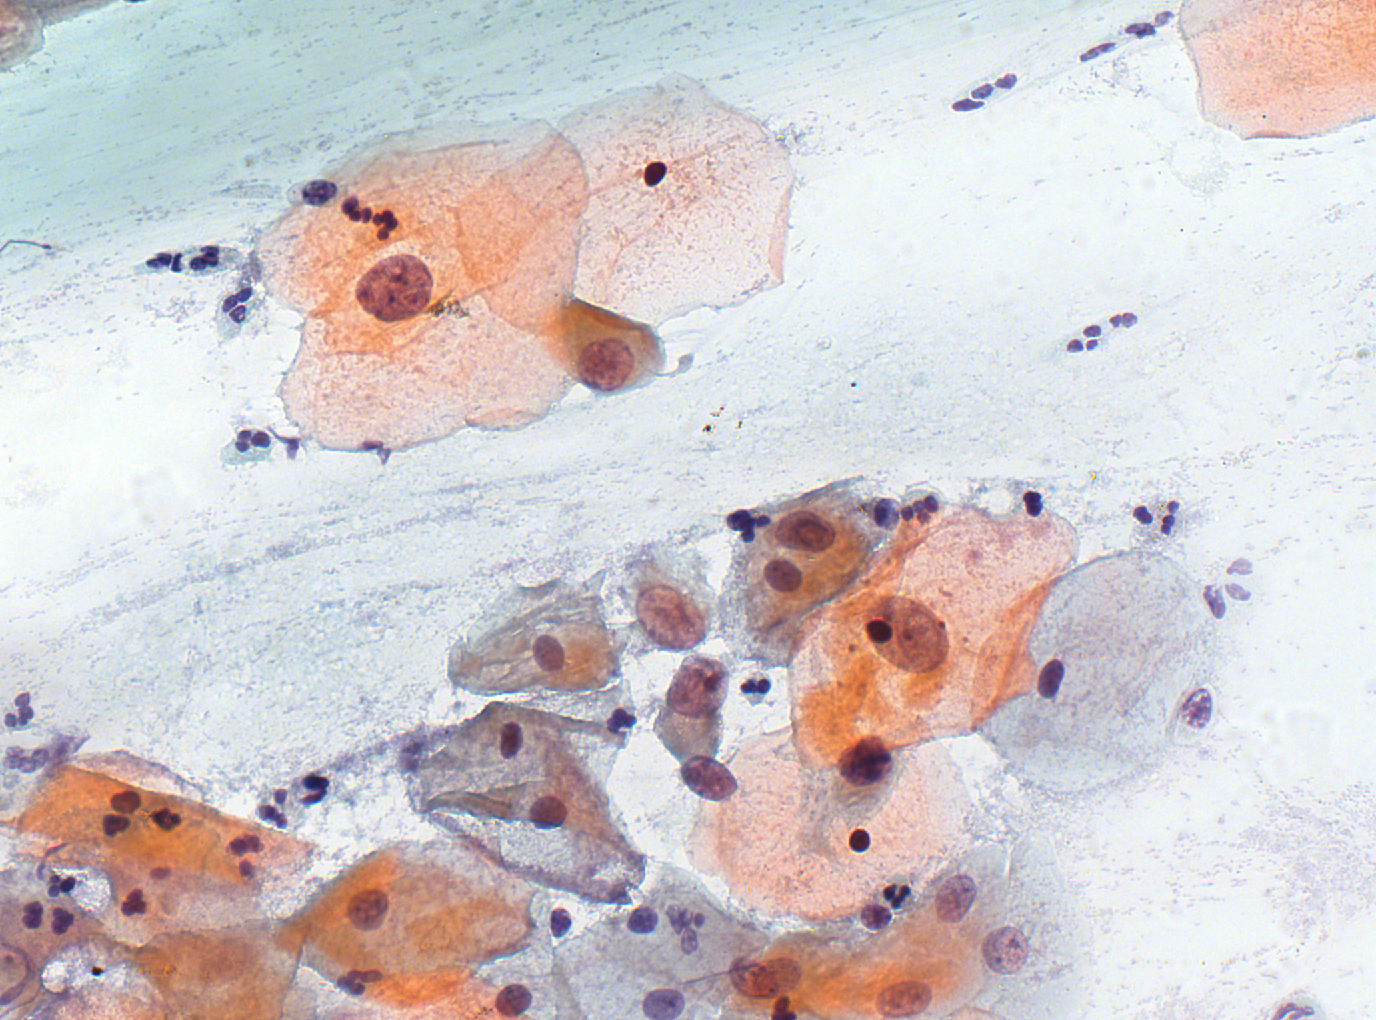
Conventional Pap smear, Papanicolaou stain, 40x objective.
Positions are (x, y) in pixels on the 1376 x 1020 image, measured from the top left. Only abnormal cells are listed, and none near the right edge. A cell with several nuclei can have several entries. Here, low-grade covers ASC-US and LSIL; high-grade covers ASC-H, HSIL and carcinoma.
1. Low-grade: (399, 285)
2. Low-grade: (600, 368)
3. Low-grade: (809, 533)
4. Low-grade: (665, 614)
5. Low-grade: (907, 637)
6. Low-grade: (703, 684)
7. Low-grade: (712, 779)
Most severe finding listed: low-grade (ASC-US or LSIL).